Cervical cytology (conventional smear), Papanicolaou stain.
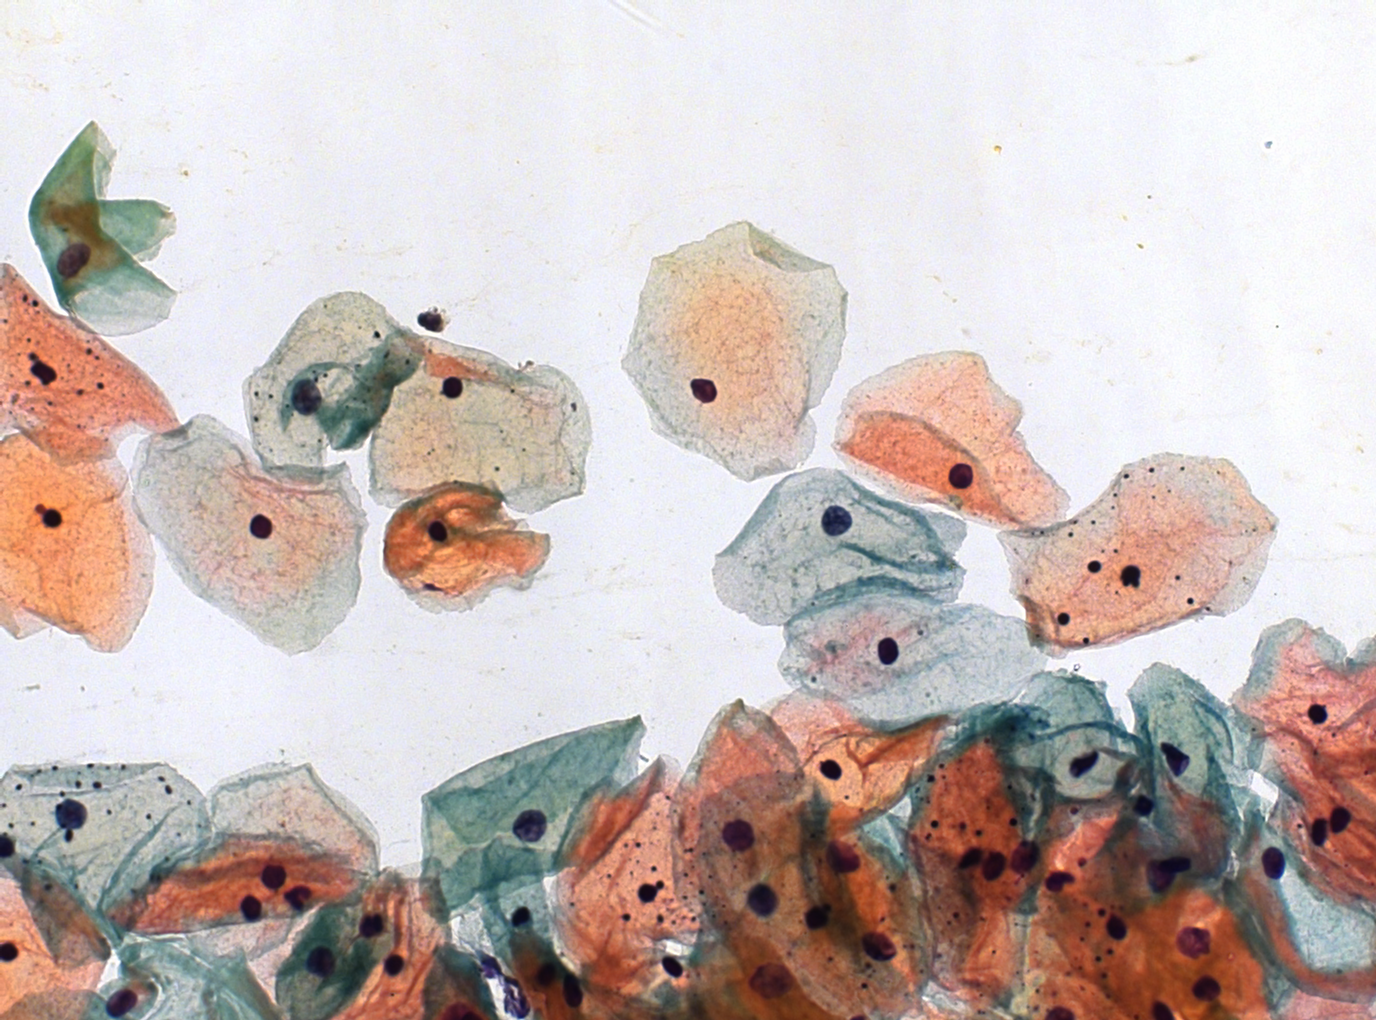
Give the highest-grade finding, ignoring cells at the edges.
Negative for intraepithelial lesion or malignancy (NILM).
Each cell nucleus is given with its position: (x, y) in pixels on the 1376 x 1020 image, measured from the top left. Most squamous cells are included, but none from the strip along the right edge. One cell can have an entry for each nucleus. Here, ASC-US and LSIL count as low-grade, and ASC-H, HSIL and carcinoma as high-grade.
Negative for intraepithelial lesion or malignancy (NILM): (75, 254); (53, 372); (707, 388); (450, 391); (309, 394); (964, 476); (840, 516); (52, 520); (262, 528); (443, 530); (1134, 578); (892, 650); (827, 764); (1087, 764); (1183, 764); (79, 810); (747, 821); (537, 827); (848, 851); (1030, 857); (1000, 859); (278, 876); (1165, 881); (1057, 884); (643, 885); (770, 896); (257, 901); (524, 910); (817, 910); (1120, 921); (375, 924); (879, 937); (1197, 942); (314, 962); (674, 963); (393, 965); (759, 979); (567, 989); (120, 997); (1163, 1010); (1056, 1018)